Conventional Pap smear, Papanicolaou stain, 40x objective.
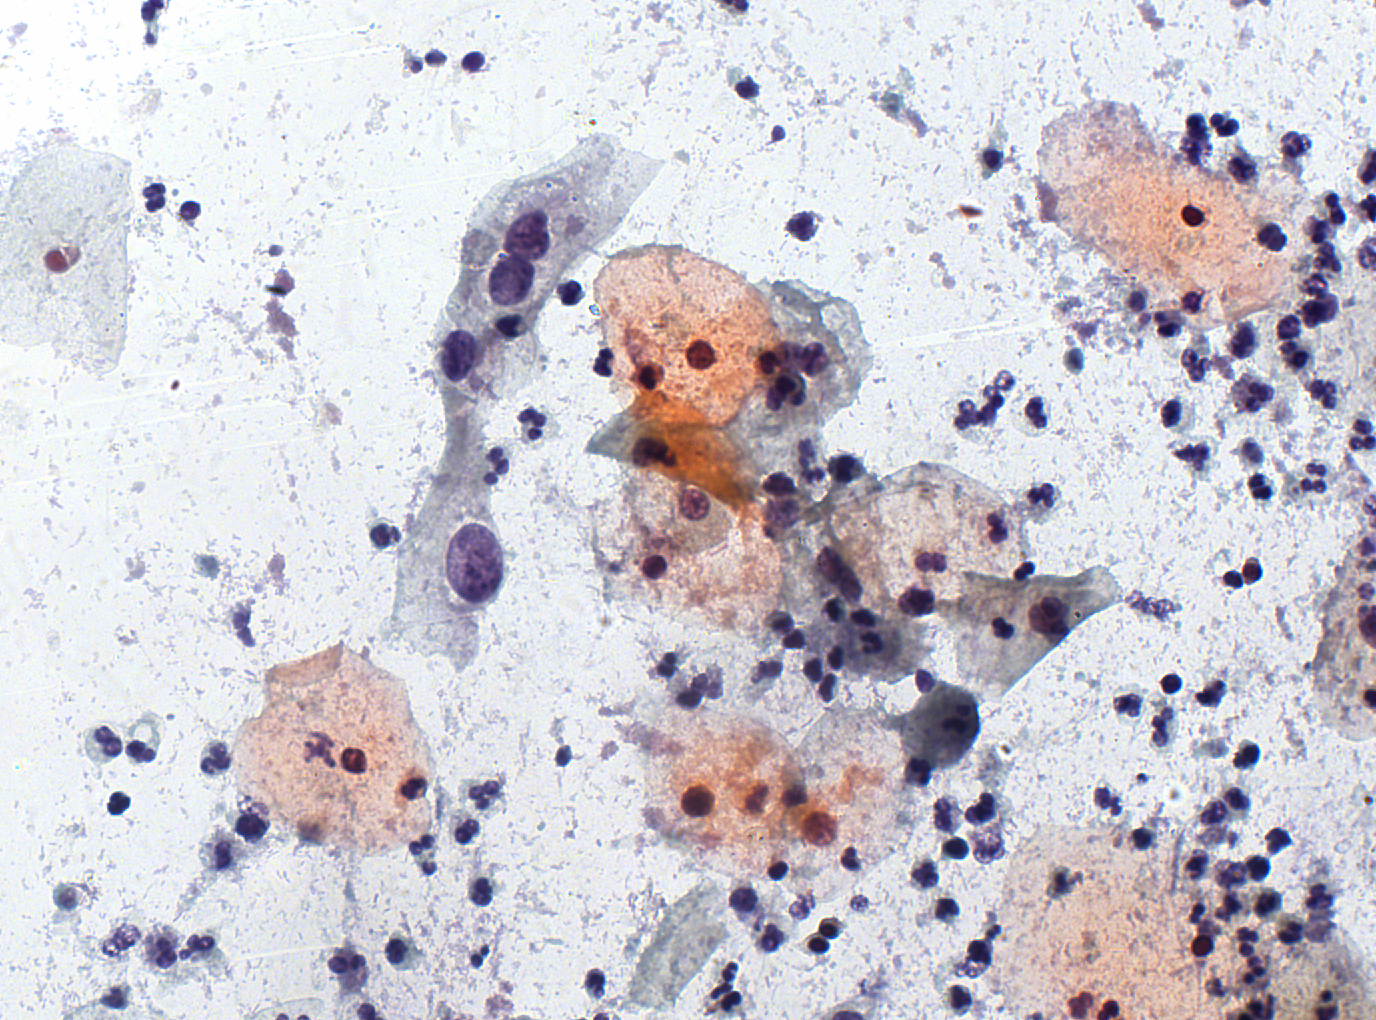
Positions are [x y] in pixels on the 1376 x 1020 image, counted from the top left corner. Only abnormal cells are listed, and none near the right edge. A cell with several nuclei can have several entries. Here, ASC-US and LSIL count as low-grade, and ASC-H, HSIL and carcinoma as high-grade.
Low-grade (ASC-US or LSIL): [527 242]; [518 275]; [458 360]; [472 553]
Most severe finding listed: low-grade range, ASC-US to LSIL.